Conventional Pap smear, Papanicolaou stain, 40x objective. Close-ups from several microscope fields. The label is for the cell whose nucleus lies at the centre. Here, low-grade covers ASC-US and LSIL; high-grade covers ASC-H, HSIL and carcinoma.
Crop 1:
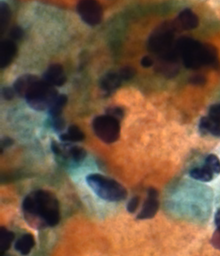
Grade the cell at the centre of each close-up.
Read as negative for intraepithelial lesion or malignancy (NILM).
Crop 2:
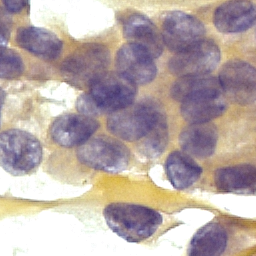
Negative for intraepithelial lesion or malignancy (NILM).